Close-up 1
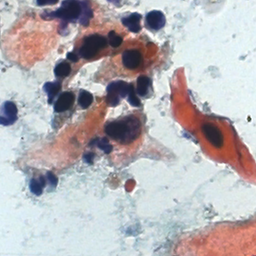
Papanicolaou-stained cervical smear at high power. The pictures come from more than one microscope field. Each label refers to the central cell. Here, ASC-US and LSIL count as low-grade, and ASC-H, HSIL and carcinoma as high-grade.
Grade: high-grade (ASC-H or worse)
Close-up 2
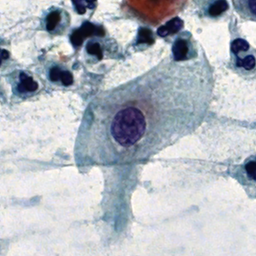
Grade: atypical or low-grade squamous change (ASC-US or LSIL)
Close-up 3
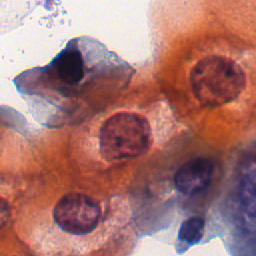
Grade: atypical or low-grade squamous change (ASC-US or LSIL)
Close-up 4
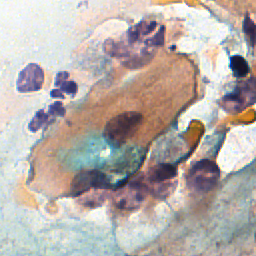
Grade: NILM